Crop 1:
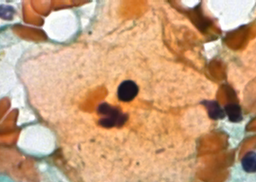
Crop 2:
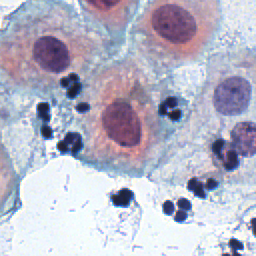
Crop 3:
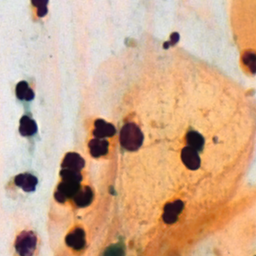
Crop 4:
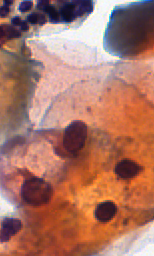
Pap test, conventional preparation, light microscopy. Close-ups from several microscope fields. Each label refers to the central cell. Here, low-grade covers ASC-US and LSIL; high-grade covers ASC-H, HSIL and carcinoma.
Crop 1: NILM
Crop 2: NILM
Crop 3: NILM
Crop 4: NILM